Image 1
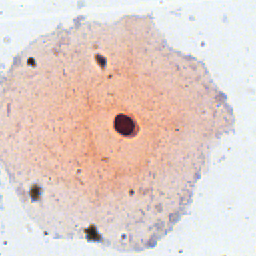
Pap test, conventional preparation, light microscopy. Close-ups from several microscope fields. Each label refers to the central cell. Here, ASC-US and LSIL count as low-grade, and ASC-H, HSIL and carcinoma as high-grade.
{"grade": "NILM"}
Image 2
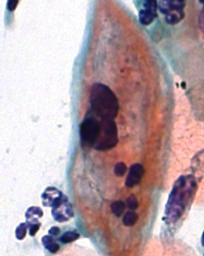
{"grade": "low-grade"}
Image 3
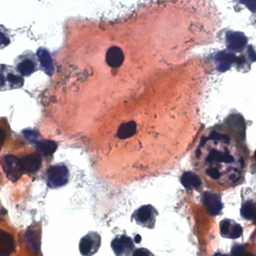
{"grade": "NILM"}
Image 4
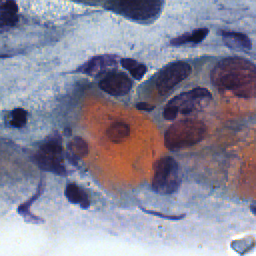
{"grade": "NILM"}
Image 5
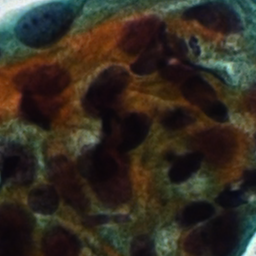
{"grade": "high-grade"}
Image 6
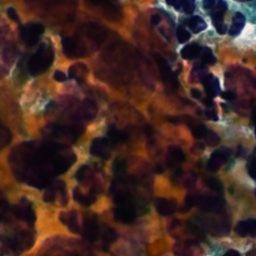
{"grade": "high-grade"}